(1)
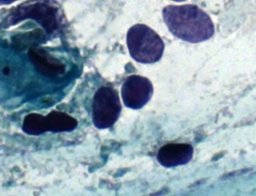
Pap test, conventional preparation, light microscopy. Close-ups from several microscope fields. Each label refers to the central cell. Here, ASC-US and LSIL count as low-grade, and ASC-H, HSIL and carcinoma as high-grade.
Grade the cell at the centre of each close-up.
Seen here: high-grade.
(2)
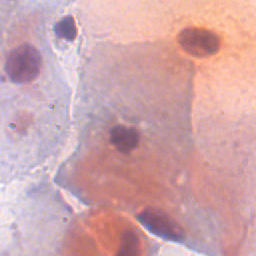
Classified as negative (NILM).
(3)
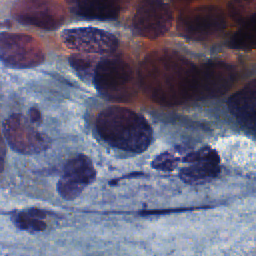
Interpretation: high-grade.
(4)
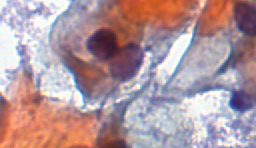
Classified as negative (NILM).